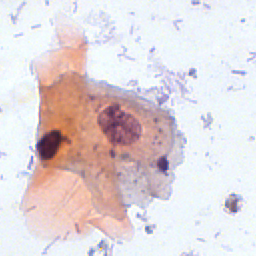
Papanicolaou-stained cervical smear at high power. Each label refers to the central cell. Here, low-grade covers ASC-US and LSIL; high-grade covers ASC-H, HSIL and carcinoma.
Read as low-grade range, ASC-US to LSIL.